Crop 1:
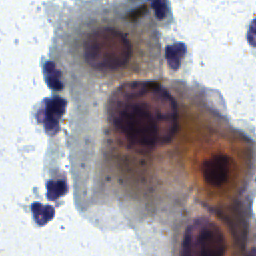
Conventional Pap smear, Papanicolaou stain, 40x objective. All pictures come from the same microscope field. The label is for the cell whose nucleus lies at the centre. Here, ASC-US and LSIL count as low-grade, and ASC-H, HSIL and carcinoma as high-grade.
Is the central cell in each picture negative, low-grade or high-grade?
Seen here: low-grade (ASC-US or LSIL).
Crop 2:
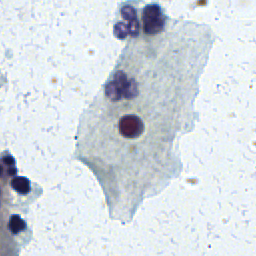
Interpretation: negative (NILM).
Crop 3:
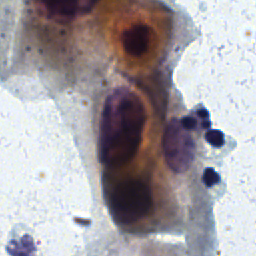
Low-grade (ASC-US or LSIL).
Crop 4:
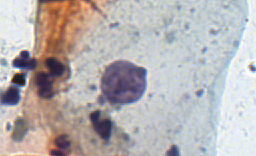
Interpretation: negative (NILM).